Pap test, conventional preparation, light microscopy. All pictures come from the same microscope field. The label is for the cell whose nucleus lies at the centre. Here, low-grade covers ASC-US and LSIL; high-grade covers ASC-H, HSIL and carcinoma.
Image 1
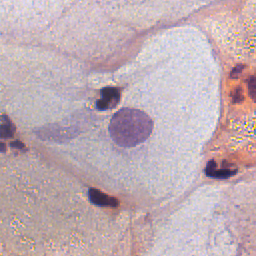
Classified as negative for intraepithelial lesion or malignancy (NILM).
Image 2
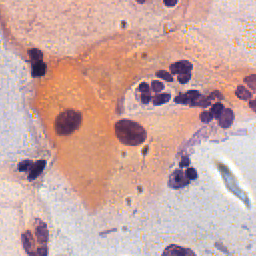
Seen here: negative for intraepithelial lesion or malignancy (NILM).
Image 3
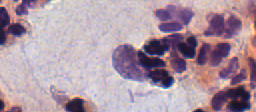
Seen here: negative for intraepithelial lesion or malignancy (NILM).
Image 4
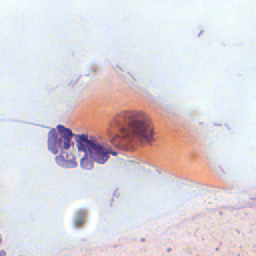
Interpretation: low-grade.
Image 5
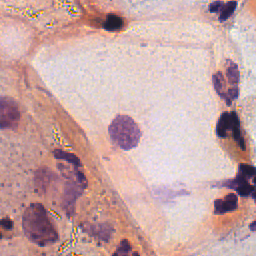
Read as negative for intraepithelial lesion or malignancy (NILM).